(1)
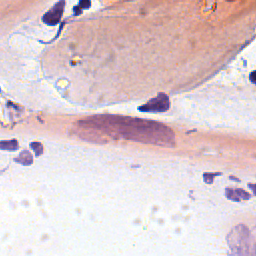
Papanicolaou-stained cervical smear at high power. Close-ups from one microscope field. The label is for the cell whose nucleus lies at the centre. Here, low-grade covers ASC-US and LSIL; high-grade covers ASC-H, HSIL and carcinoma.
{"grade": "low-grade"}
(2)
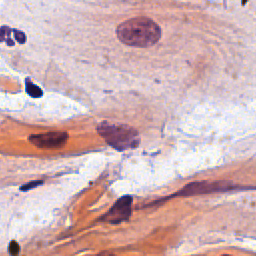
{"grade": "NILM"}